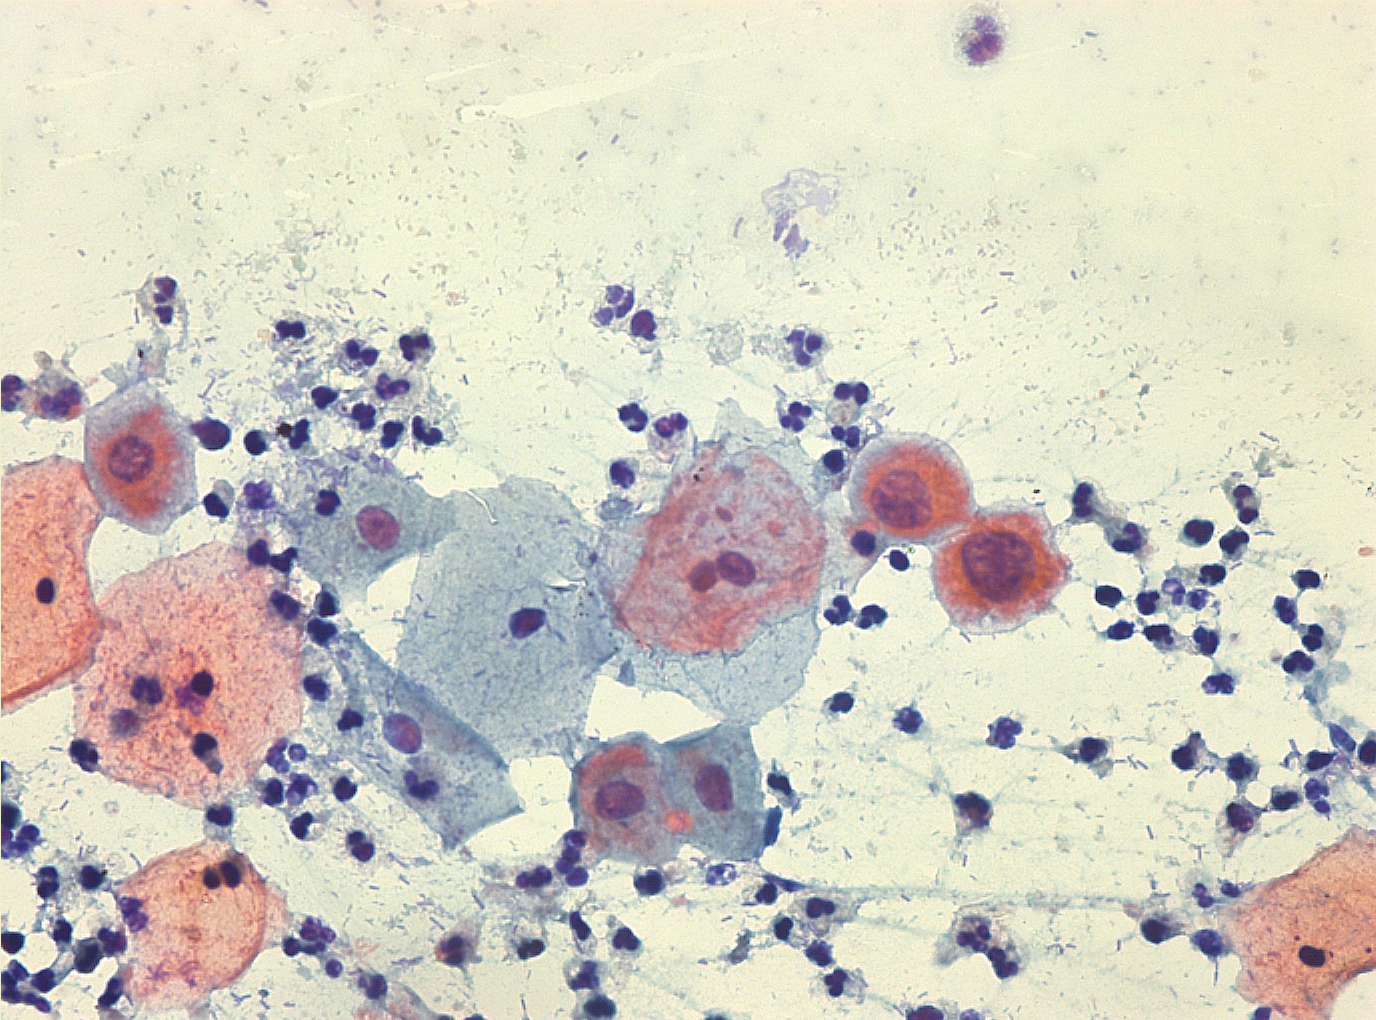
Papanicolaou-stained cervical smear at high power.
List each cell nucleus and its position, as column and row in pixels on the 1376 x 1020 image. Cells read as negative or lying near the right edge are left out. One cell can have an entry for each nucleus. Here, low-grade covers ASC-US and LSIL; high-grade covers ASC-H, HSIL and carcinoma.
High-grade (ASC-H or worse) at column 130, row 458
High-grade (ASC-H or worse) at column 901, row 499
High-grade (ASC-H or worse) at column 999, row 562
Highest grade among these cells: high-grade squamous abnormality (ASC-H, HSIL or carcinoma).